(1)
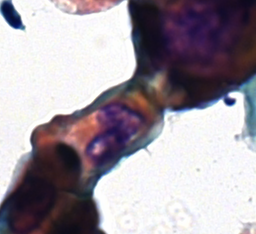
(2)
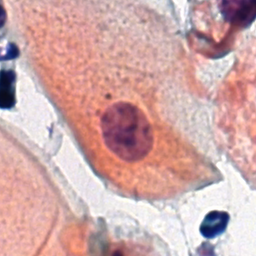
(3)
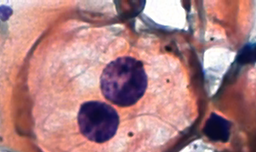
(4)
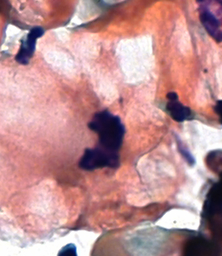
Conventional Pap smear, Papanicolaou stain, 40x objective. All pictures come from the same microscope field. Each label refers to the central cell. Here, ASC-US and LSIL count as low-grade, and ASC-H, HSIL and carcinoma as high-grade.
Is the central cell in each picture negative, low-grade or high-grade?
Image 1: low-grade (ASC-US or LSIL)
Image 2: low-grade (ASC-US or LSIL)
Image 3: low-grade (ASC-US or LSIL)
Image 4: low-grade (ASC-US or LSIL)